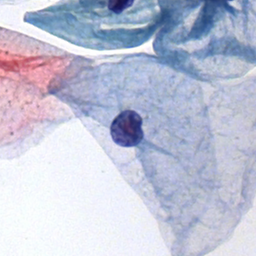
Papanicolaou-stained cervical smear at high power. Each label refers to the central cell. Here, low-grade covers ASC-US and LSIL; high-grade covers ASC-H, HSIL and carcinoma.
Seen here: negative for intraepithelial lesion or malignancy (NILM).